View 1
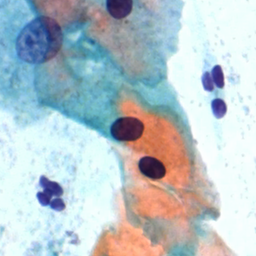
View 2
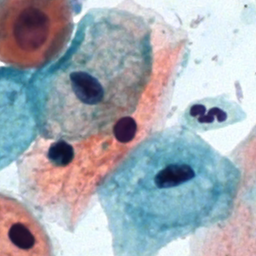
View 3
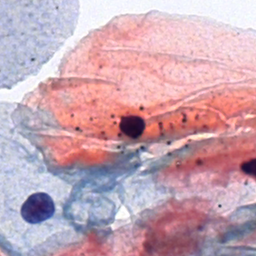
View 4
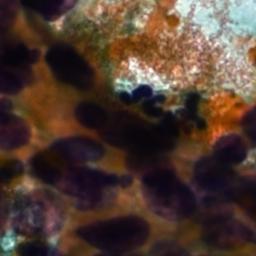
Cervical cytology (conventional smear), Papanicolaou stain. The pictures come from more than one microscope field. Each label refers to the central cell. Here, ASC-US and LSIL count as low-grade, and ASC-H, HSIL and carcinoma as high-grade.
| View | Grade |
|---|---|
| 1 | negative (NILM) |
| 2 | negative (NILM) |
| 3 | negative (NILM) |
| 4 | high-grade squamous abnormality (ASC-H, HSIL or carcinoma) |